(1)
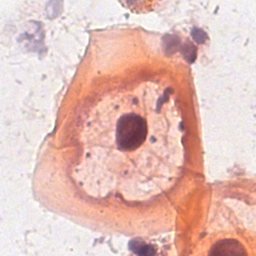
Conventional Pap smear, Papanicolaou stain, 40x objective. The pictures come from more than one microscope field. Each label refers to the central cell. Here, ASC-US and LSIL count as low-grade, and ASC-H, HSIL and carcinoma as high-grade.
Low-grade.
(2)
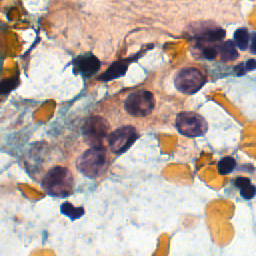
Interpretation: negative for intraepithelial lesion or malignancy (NILM).
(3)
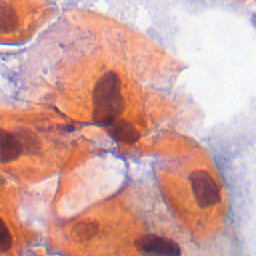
Classified as negative for intraepithelial lesion or malignancy (NILM).
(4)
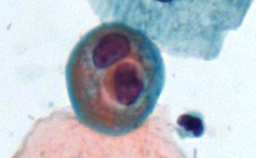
Interpretation: low-grade.